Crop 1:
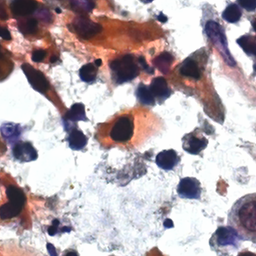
Pap test, conventional preparation, light microscopy.
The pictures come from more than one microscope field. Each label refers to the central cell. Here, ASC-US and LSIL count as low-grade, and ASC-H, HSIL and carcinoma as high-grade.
Read as negative (NILM).
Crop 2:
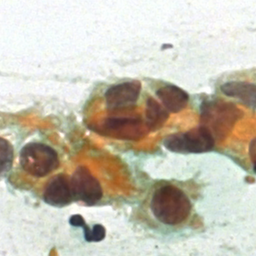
Classified as high-grade.